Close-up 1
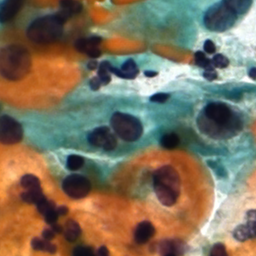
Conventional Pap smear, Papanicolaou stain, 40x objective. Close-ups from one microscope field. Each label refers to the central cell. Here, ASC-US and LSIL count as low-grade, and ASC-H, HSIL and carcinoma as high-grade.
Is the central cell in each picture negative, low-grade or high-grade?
Interpretation: negative for intraepithelial lesion or malignancy (NILM).
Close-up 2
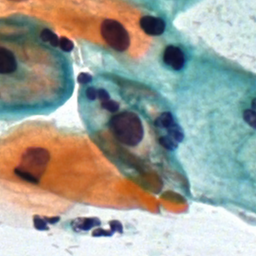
Classified as negative for intraepithelial lesion or malignancy (NILM).
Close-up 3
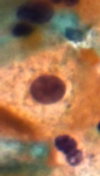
Interpretation: negative for intraepithelial lesion or malignancy (NILM).